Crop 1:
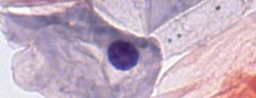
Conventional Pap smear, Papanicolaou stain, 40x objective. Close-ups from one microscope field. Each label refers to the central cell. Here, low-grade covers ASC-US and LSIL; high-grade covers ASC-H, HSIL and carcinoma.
Classified as negative for intraepithelial lesion or malignancy (NILM).
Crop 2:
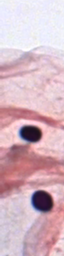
Read as negative for intraepithelial lesion or malignancy (NILM).
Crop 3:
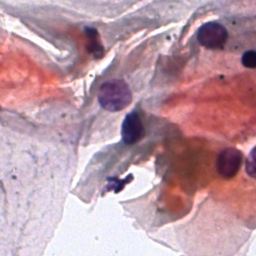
Interpretation: negative for intraepithelial lesion or malignancy (NILM).
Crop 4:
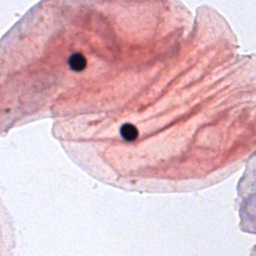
Seen here: negative for intraepithelial lesion or malignancy (NILM).
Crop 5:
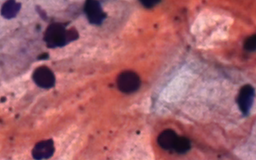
Read as negative for intraepithelial lesion or malignancy (NILM).